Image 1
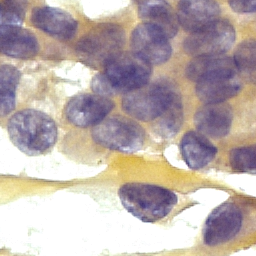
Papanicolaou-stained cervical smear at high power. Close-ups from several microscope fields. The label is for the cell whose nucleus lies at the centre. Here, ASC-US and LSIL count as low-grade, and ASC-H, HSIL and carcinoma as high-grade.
{"grade": "NILM"}
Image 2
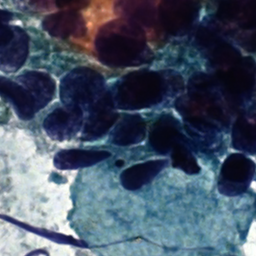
{"grade": "high-grade"}
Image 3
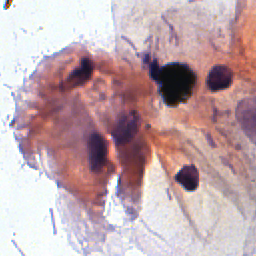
{"grade": "NILM"}
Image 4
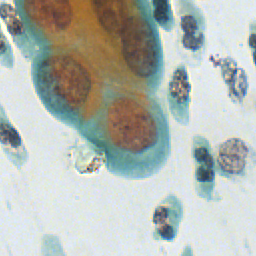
{"grade": "high-grade"}
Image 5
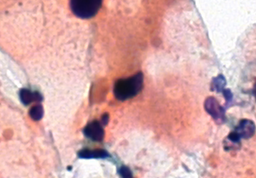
{"grade": "NILM"}
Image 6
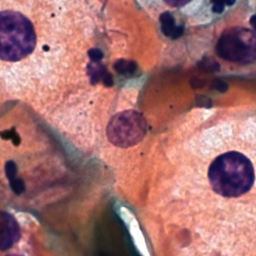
{"grade": "low-grade"}